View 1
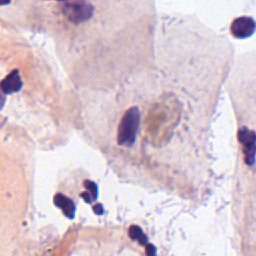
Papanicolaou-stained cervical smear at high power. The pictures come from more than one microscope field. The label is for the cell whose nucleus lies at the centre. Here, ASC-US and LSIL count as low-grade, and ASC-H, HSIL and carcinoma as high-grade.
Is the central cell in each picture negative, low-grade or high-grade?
Read as NILM.
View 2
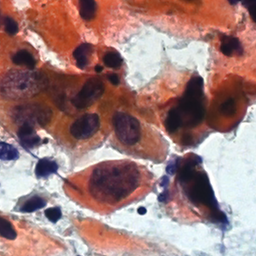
Seen here: high-grade range, ASC-H to squamous cell carcinoma.
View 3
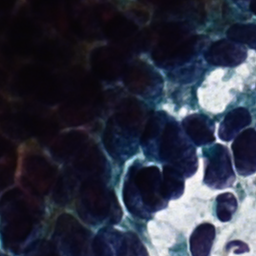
Read as high-grade range, ASC-H to squamous cell carcinoma.
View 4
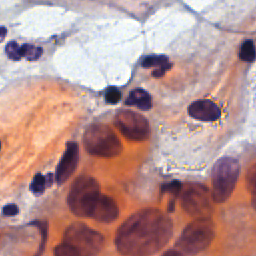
Classified as NILM.
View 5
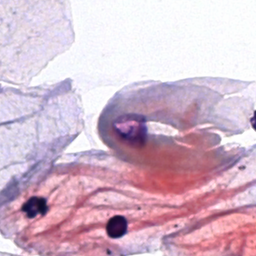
Read as NILM.